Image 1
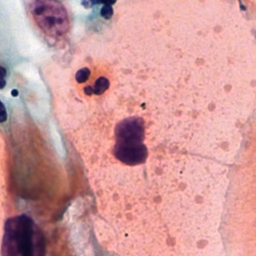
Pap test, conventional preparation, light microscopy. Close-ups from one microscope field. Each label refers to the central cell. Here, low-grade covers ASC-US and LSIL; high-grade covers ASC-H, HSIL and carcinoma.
{"grade": "NILM"}
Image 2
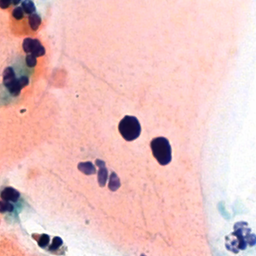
{"grade": "NILM"}